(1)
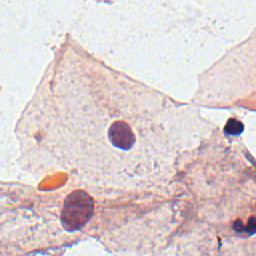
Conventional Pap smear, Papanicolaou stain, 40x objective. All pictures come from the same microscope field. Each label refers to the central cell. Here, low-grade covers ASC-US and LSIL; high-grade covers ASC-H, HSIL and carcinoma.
Read as negative for intraepithelial lesion or malignancy (NILM).
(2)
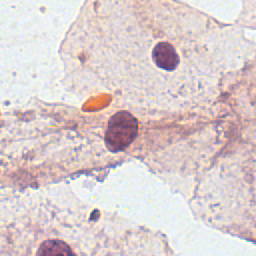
Interpretation: negative for intraepithelial lesion or malignancy (NILM).